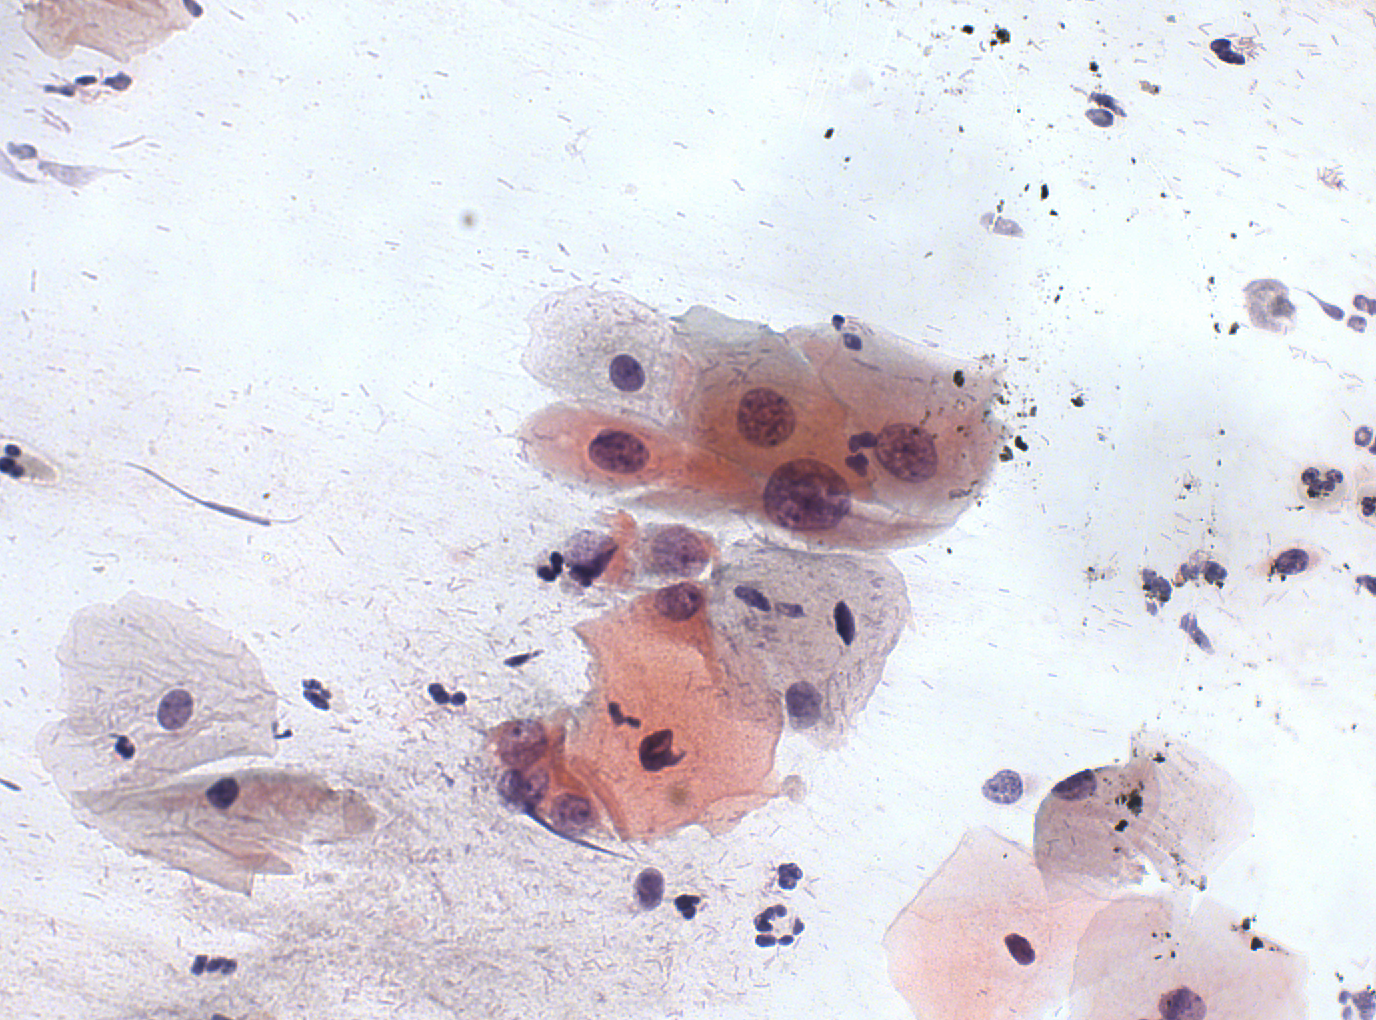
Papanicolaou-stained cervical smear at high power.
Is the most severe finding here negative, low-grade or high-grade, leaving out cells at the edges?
Low-grade range, ASC-US to LSIL.
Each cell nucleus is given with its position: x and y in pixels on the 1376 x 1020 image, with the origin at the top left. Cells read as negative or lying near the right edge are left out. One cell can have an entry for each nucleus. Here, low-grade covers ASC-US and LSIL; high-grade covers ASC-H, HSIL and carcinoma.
Atypical or low-grade squamous change (ASC-US or LSIL): x=763, y=414; x=624, y=441; x=903, y=447; x=800, y=499; x=593, y=545; x=672, y=550; x=684, y=610; x=535, y=744; x=660, y=752; x=520, y=784; x=587, y=817